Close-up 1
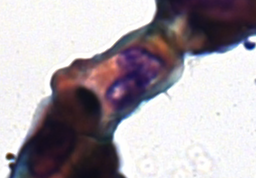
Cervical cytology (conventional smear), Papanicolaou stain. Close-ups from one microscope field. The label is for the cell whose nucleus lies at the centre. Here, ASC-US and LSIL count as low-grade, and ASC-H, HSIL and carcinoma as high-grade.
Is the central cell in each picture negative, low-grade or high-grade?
Classified as low-grade (ASC-US or LSIL).
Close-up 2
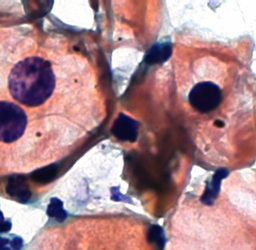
Read as low-grade (ASC-US or LSIL).
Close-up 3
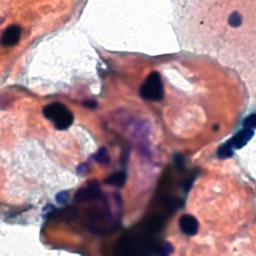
Interpretation: low-grade (ASC-US or LSIL).
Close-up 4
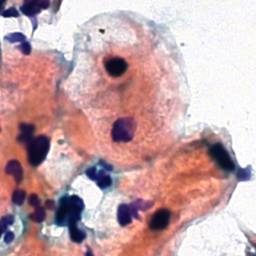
Classified as negative (NILM).
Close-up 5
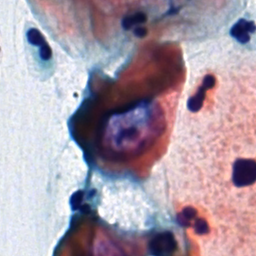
Low-grade (ASC-US or LSIL).